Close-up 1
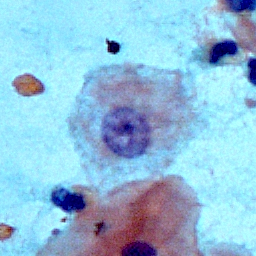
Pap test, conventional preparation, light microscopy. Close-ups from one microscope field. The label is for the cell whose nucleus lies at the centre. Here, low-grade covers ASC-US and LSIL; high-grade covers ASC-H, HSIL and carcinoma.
Atypical or low-grade squamous change (ASC-US or LSIL).
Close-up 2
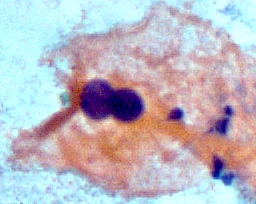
Seen here: atypical or low-grade squamous change (ASC-US or LSIL).
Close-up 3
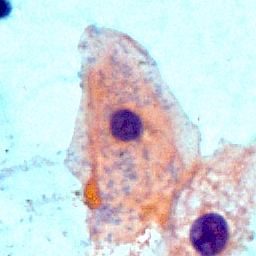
Seen here: negative (NILM).
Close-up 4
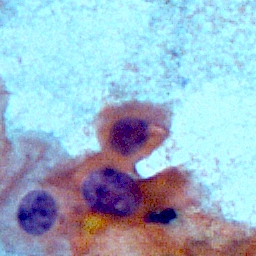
Seen here: negative (NILM).